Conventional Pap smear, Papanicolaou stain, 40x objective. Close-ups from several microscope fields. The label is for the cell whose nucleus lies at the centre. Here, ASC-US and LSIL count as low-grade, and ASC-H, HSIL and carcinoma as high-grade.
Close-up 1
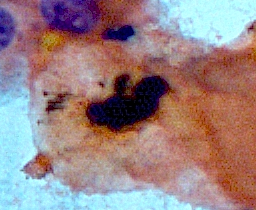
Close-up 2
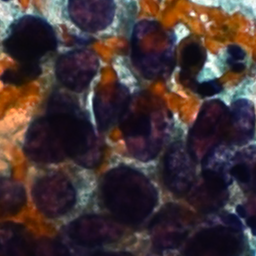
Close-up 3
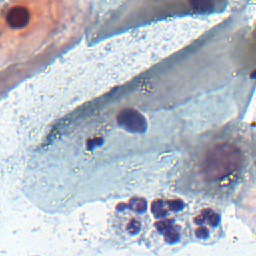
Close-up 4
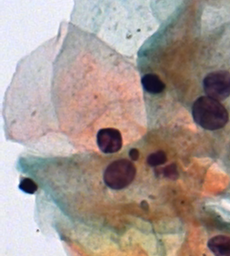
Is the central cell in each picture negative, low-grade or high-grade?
Close-up 1: low-grade
Close-up 2: high-grade
Close-up 3: NILM
Close-up 4: NILM